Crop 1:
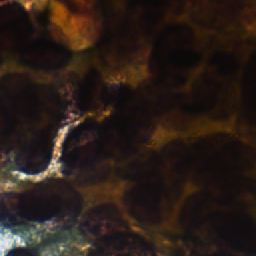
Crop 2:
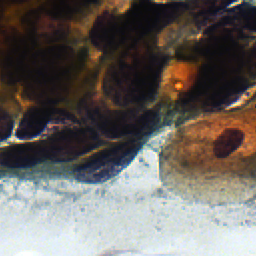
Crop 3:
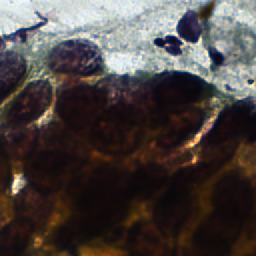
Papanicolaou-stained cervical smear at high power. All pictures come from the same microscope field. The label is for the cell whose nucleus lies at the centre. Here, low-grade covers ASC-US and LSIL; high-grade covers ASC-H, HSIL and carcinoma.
Crop 1: high-grade range, ASC-H to squamous cell carcinoma
Crop 2: high-grade range, ASC-H to squamous cell carcinoma
Crop 3: high-grade range, ASC-H to squamous cell carcinoma